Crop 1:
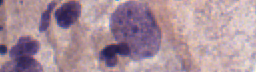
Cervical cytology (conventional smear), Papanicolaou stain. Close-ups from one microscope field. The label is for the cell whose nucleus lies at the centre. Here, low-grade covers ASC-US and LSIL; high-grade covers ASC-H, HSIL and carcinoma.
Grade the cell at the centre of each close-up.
Seen here: atypical or low-grade squamous change (ASC-US or LSIL).
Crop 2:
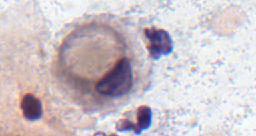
Negative (NILM).
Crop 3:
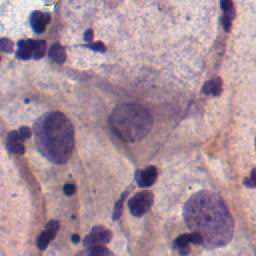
Seen here: atypical or low-grade squamous change (ASC-US or LSIL).
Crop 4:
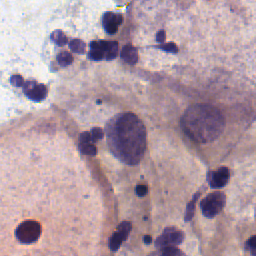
Interpretation: atypical or low-grade squamous change (ASC-US or LSIL).